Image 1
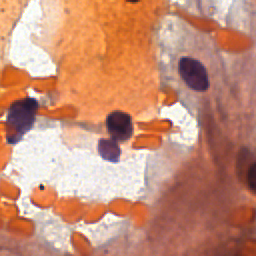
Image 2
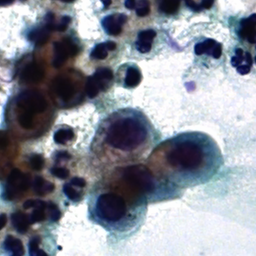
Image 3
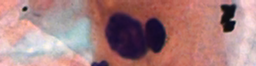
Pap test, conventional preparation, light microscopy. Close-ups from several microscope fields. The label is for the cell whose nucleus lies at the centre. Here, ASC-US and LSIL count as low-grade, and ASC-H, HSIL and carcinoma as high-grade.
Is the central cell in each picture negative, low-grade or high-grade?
Image 1: negative (NILM)
Image 2: high-grade squamous abnormality (ASC-H, HSIL or carcinoma)
Image 3: low-grade